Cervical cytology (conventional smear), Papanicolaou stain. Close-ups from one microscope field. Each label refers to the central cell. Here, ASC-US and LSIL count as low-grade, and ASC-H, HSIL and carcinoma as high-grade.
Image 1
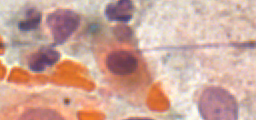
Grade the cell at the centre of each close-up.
Read as NILM.
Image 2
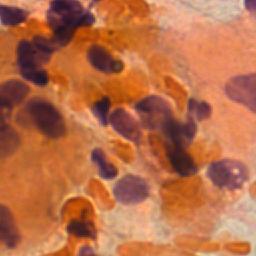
Interpretation: NILM.
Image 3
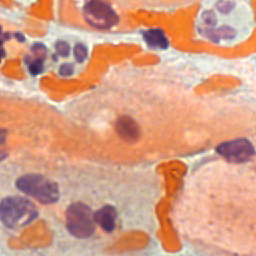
Read as NILM.
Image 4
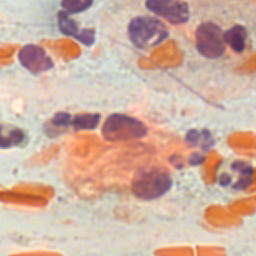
Read as NILM.
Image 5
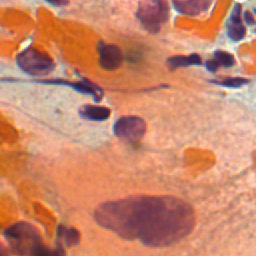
Classified as NILM.
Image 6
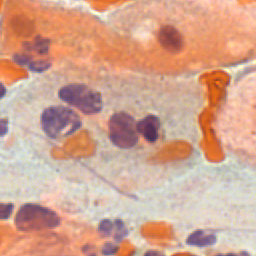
NILM.
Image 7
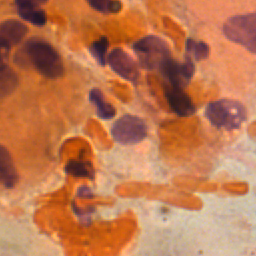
Classified as NILM.
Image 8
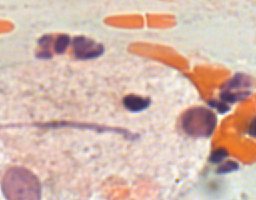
Seen here: NILM.